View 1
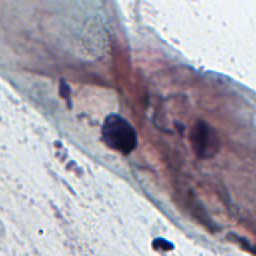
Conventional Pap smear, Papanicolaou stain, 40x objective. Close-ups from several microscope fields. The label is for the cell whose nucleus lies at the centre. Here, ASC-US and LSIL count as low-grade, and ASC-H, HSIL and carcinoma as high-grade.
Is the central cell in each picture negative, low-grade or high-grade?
Seen here: NILM.
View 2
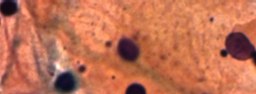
Interpretation: NILM.
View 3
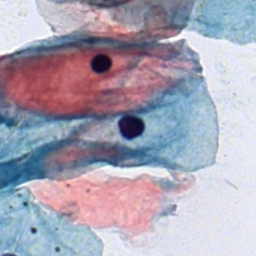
Read as NILM.
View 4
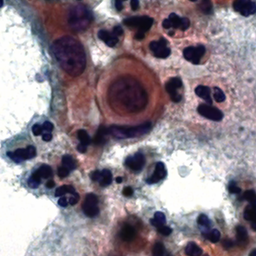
Classified as high-grade.